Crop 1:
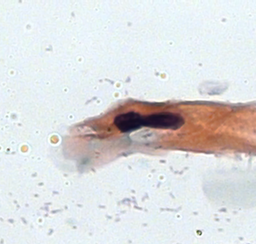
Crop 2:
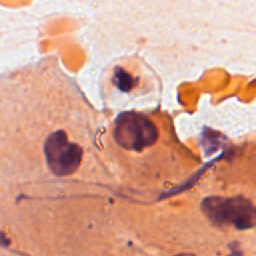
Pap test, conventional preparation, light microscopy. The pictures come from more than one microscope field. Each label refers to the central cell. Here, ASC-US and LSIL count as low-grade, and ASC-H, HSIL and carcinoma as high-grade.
Crop 1: atypical or low-grade squamous change (ASC-US or LSIL)
Crop 2: atypical or low-grade squamous change (ASC-US or LSIL)